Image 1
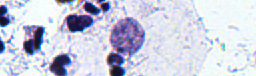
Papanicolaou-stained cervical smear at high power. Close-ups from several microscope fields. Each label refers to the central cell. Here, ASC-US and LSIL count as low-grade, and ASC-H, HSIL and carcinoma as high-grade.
Read as negative for intraepithelial lesion or malignancy (NILM).
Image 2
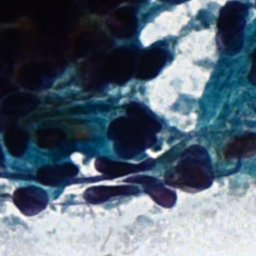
Interpretation: high-grade.
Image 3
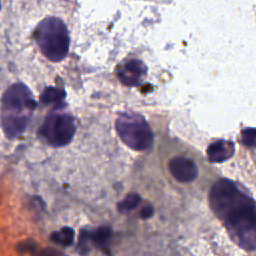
Interpretation: negative for intraepithelial lesion or malignancy (NILM).